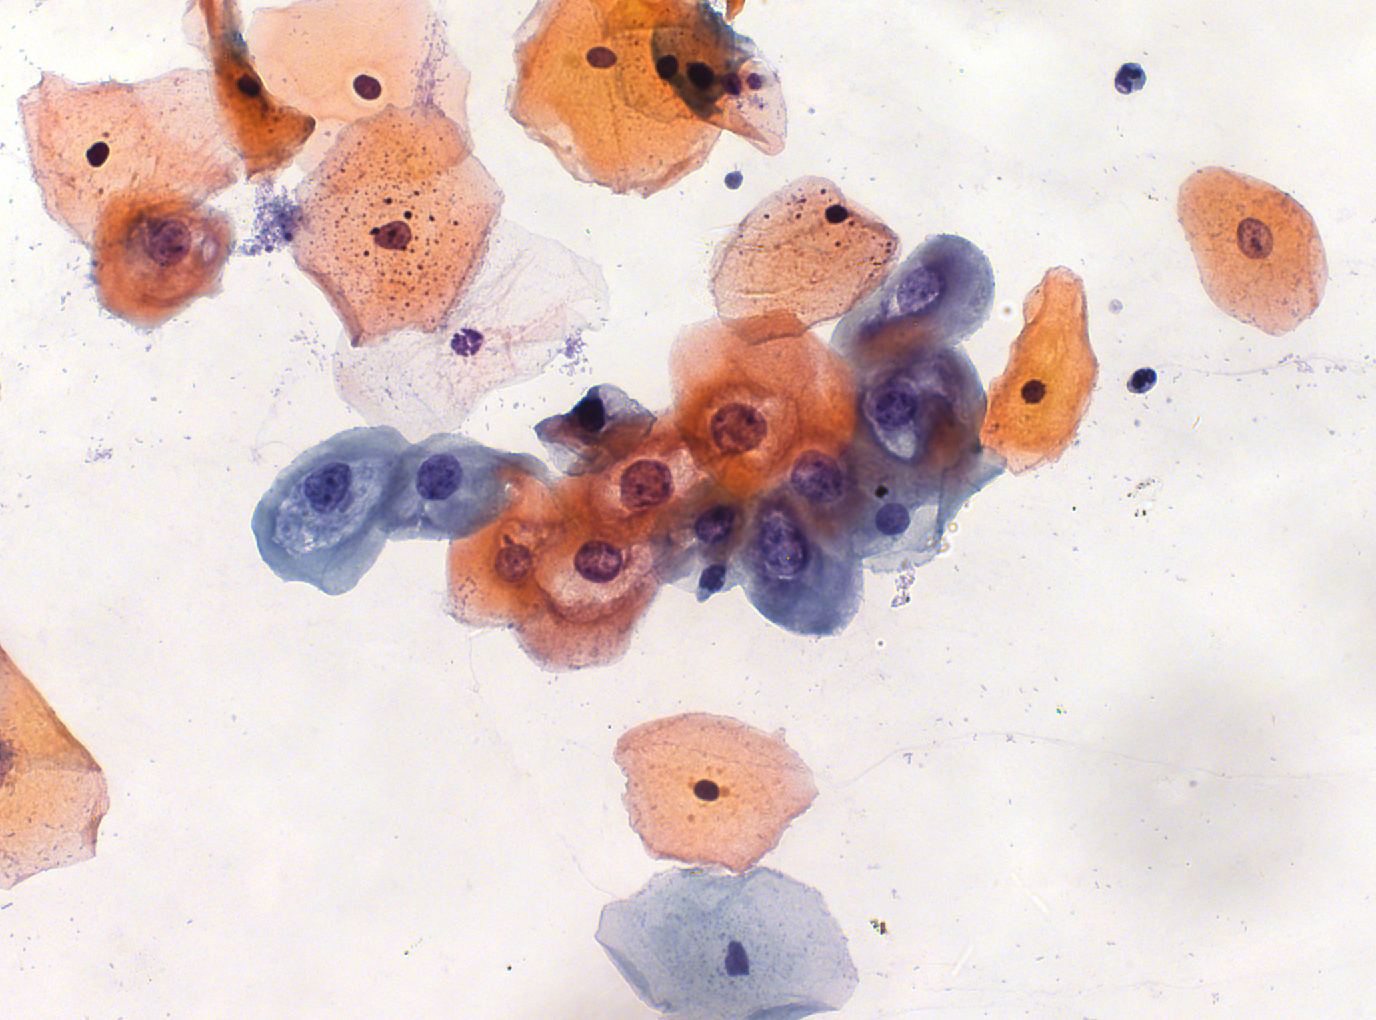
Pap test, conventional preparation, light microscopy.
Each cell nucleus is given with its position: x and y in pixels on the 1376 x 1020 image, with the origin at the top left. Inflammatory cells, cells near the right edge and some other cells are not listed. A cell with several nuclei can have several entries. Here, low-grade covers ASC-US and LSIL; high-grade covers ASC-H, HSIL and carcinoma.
Low-grade: x=169, y=245; x=924, y=281; x=900, y=403; x=593, y=413; x=737, y=436; x=822, y=470; x=449, y=475; x=649, y=476; x=332, y=481; x=712, y=525; x=783, y=551; x=605, y=560; x=522, y=561
NILM: x=608, y=48; x=670, y=69; x=699, y=70; x=368, y=85; x=249, y=88; x=102, y=152; x=833, y=218; x=1254, y=237; x=404, y=244; x=467, y=340; x=1029, y=388; x=708, y=785; x=733, y=957
Listed nuclei by grade: 13 NILM and 13 low-grade.
Highest grade among these cells: low-grade (ASC-US or LSIL).